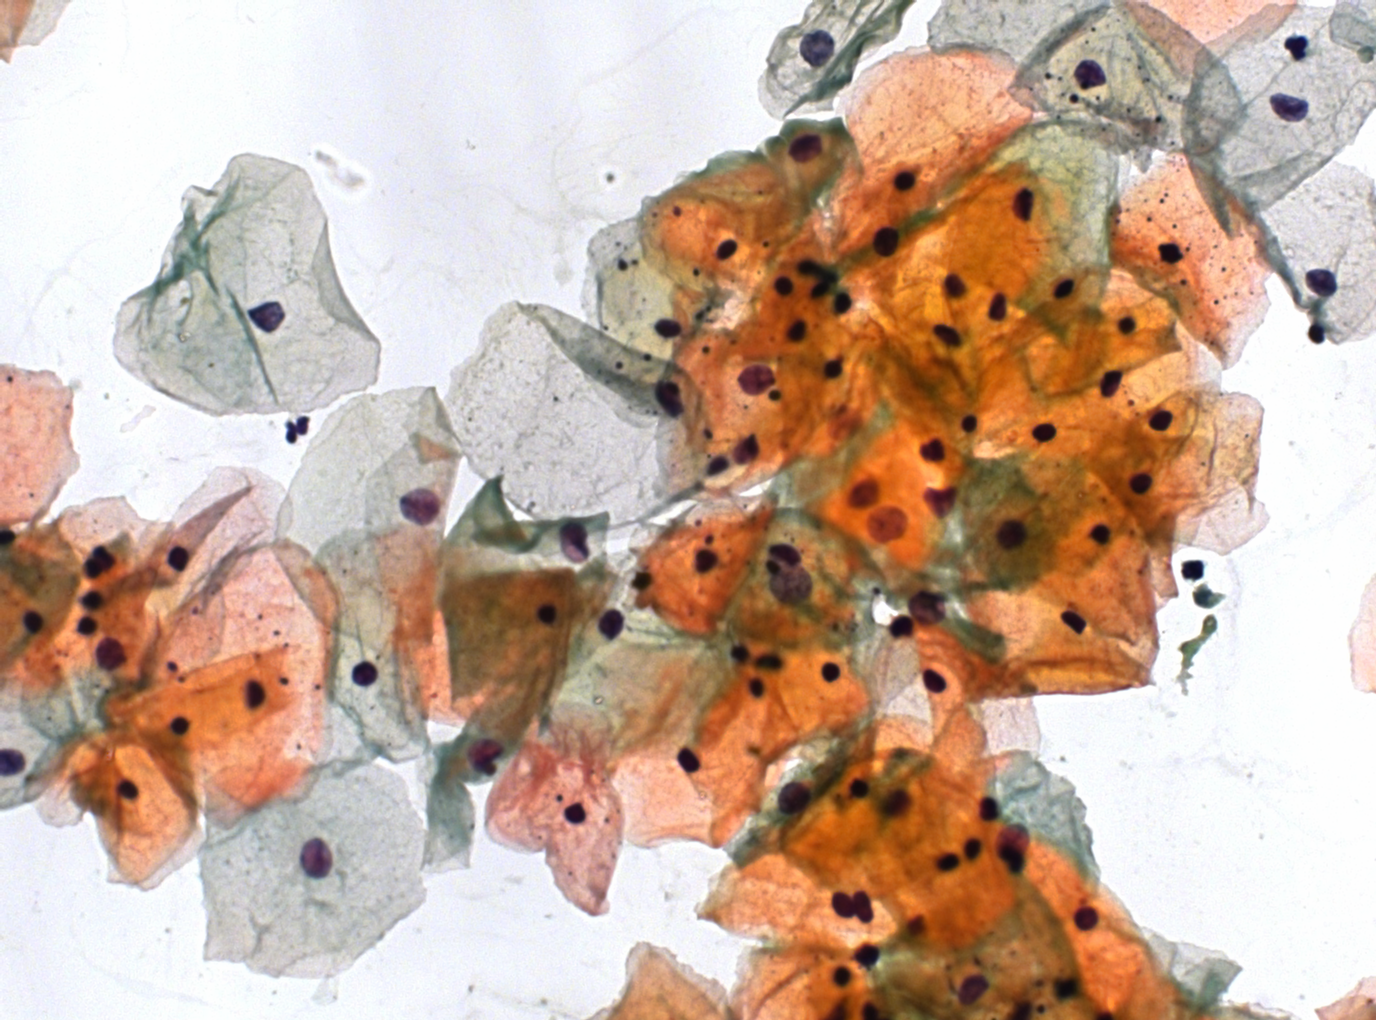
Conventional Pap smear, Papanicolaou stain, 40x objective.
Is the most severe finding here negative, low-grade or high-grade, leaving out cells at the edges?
Negative for intraepithelial lesion or malignancy (NILM).
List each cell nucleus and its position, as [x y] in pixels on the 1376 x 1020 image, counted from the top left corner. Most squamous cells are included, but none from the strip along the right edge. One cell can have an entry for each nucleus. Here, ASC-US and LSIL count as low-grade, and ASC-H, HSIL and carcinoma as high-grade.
NILM at [820 47]
NILM at [1092 73]
NILM at [807 140]
NILM at [911 178]
NILM at [1025 203]
NILM at [891 240]
NILM at [728 251]
NILM at [1173 254]
NILM at [271 314]
NILM at [1129 324]
NILM at [669 329]
NILM at [754 374]
NILM at [1111 384]
NILM at [671 394]
NILM at [1164 417]
NILM at [1047 427]
NILM at [1143 481]
NILM at [871 494]
NILM at [941 498]
NILM at [422 507]
NILM at [895 527]
NILM at [1019 530]
NILM at [578 540]
NILM at [179 559]
NILM at [791 581]
NILM at [930 602]
NILM at [550 613]
NILM at [36 620]
NILM at [1076 621]
NILM at [617 624]
NILM at [110 651]
NILM at [364 675]
NILM at [939 680]
NILM at [257 694]
NILM at [182 726]
NILM at [486 755]
NILM at [12 759]
NILM at [693 760]
NILM at [862 784]
NILM at [129 791]
NILM at [795 797]
NILM at [580 810]
NILM at [1013 840]
NILM at [319 856]
NILM at [846 904]
NILM at [866 905]
NILM at [1087 921]
NILM at [980 986]
Listed nuclei by grade: 48 NILM.